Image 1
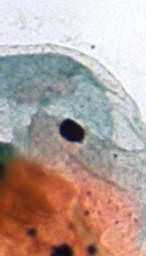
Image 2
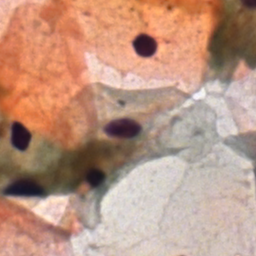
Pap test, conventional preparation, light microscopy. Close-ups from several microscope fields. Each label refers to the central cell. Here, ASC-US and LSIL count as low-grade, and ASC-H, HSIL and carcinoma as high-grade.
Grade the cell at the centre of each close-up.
Image 1: NILM
Image 2: NILM